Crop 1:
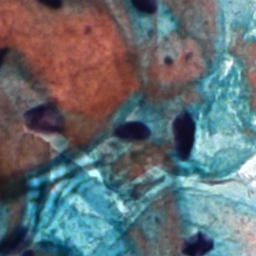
Conventional Pap smear, Papanicolaou stain, 40x objective.
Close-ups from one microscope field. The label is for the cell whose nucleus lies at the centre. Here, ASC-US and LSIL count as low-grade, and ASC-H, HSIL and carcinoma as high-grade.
Seen here: negative for intraepithelial lesion or malignancy (NILM).
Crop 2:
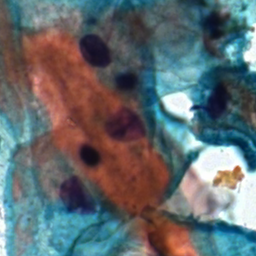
Interpretation: negative for intraepithelial lesion or malignancy (NILM).
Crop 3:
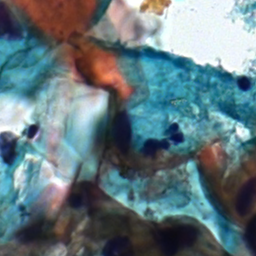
Seen here: negative for intraepithelial lesion or malignancy (NILM).
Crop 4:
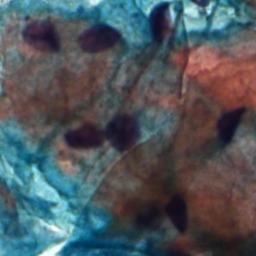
Classified as negative for intraepithelial lesion or malignancy (NILM).
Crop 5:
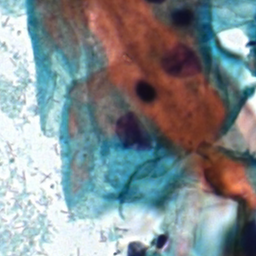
Classified as negative for intraepithelial lesion or malignancy (NILM).